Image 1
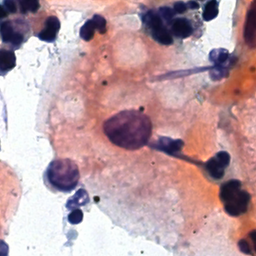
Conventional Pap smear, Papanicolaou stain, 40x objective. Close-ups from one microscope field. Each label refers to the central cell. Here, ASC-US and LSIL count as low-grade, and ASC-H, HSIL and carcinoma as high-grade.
Interpretation: low-grade range, ASC-US to LSIL.
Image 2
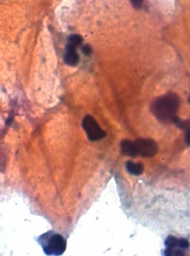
Interpretation: negative (NILM).
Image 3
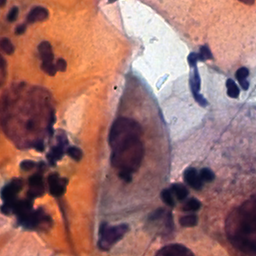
Low-grade range, ASC-US to LSIL.
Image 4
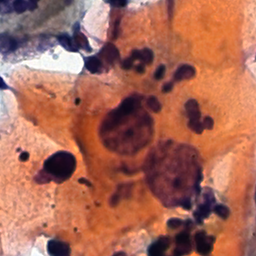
Classified as low-grade range, ASC-US to LSIL.